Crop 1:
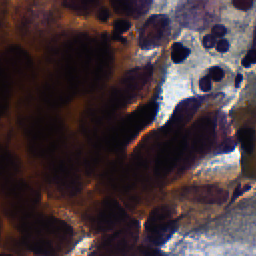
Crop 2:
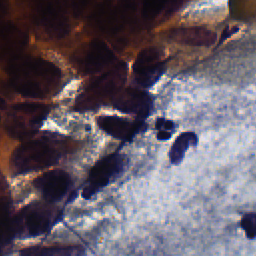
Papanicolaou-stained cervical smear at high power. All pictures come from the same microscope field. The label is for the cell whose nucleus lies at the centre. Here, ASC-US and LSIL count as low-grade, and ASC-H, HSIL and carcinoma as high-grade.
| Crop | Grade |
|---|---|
| 1 | high-grade squamous abnormality (ASC-H, HSIL or carcinoma) |
| 2 | high-grade squamous abnormality (ASC-H, HSIL or carcinoma) |